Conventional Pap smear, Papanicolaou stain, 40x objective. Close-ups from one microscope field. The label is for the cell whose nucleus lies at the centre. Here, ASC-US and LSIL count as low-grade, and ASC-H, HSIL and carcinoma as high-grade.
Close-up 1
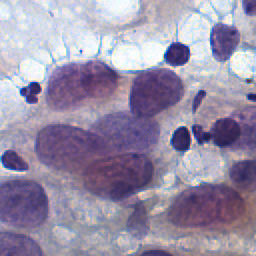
{"grade": "high-grade"}
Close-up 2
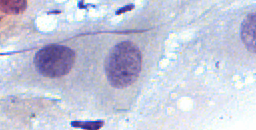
{"grade": "NILM"}
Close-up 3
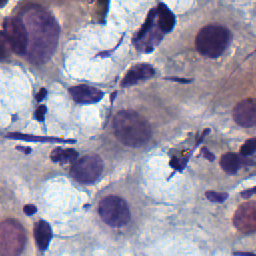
{"grade": "NILM"}
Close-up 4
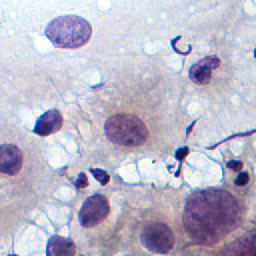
{"grade": "NILM"}